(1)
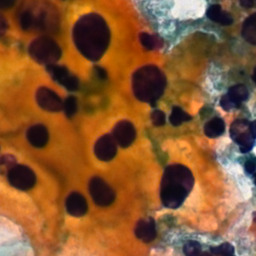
Cervical cytology (conventional smear), Papanicolaou stain.
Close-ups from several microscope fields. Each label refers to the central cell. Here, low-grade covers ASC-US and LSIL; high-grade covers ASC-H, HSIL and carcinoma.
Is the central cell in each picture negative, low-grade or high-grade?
Low-grade range, ASC-US to LSIL.
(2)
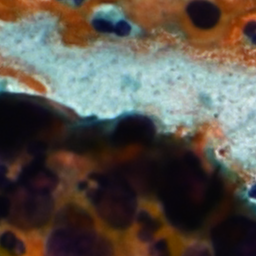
Seen here: high-grade range, ASC-H to squamous cell carcinoma.
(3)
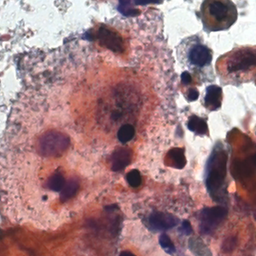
Seen here: negative (NILM).
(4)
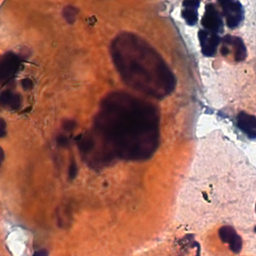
Low-grade range, ASC-US to LSIL.
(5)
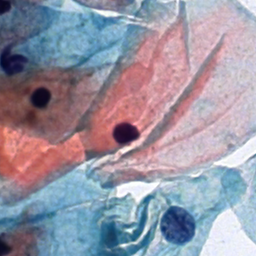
Classified as negative (NILM).
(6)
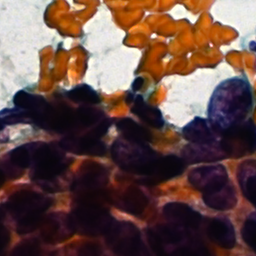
Read as high-grade range, ASC-H to squamous cell carcinoma.
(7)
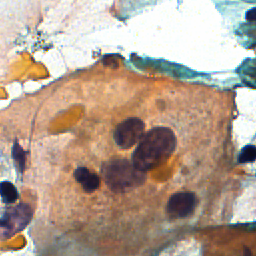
Read as negative (NILM).
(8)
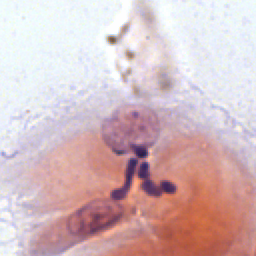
Low-grade range, ASC-US to LSIL.